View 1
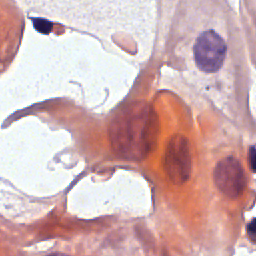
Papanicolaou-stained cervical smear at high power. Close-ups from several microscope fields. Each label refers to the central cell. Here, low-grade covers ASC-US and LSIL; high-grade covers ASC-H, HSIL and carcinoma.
Grade: low-grade range, ASC-US to LSIL
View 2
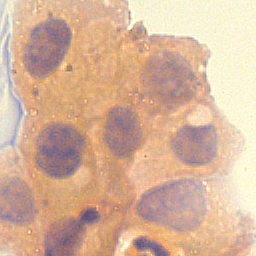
Grade: low-grade range, ASC-US to LSIL